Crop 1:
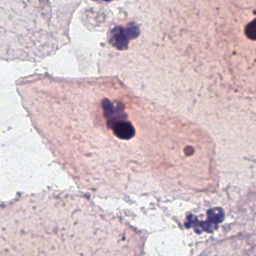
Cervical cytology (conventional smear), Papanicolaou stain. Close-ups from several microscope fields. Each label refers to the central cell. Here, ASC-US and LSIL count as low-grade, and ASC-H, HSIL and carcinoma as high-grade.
NILM.
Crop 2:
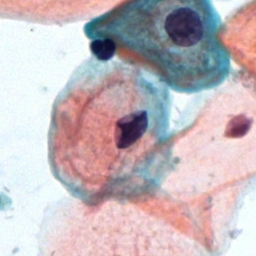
NILM.
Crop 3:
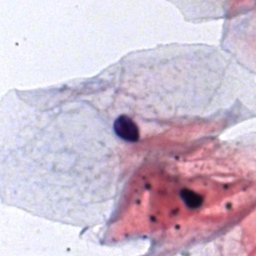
Classified as NILM.
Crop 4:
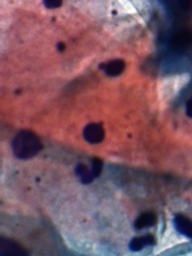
Read as NILM.
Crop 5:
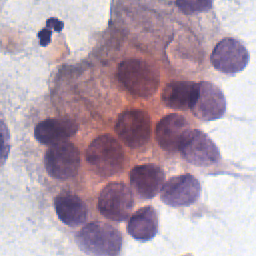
Read as NILM.
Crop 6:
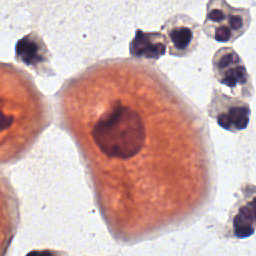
Classified as atypical or low-grade squamous change (ASC-US or LSIL).
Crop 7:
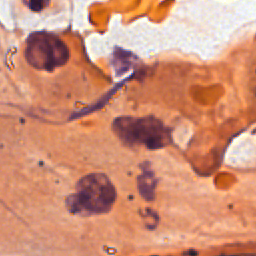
Classified as atypical or low-grade squamous change (ASC-US or LSIL).
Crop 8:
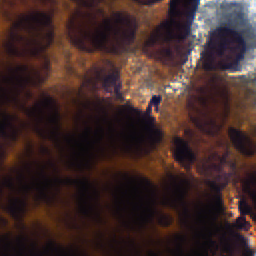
Classified as high-grade (ASC-H or worse).